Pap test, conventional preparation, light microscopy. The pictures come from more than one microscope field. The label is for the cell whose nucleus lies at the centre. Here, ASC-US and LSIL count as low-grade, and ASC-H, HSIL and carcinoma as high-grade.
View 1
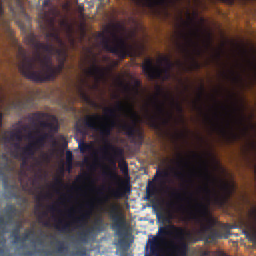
{"grade": "high-grade"}
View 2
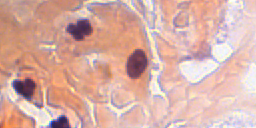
{"grade": "NILM"}
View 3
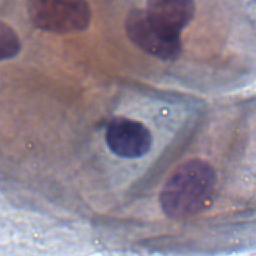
{"grade": "low-grade"}
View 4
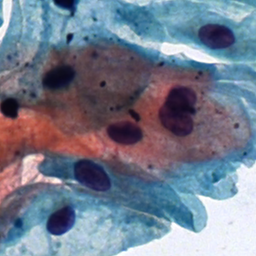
{"grade": "NILM"}